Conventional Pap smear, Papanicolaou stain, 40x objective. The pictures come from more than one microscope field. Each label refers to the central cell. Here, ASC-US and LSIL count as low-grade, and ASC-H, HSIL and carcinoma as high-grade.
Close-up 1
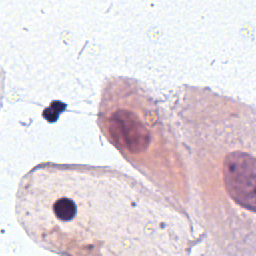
Read as atypical or low-grade squamous change (ASC-US or LSIL).
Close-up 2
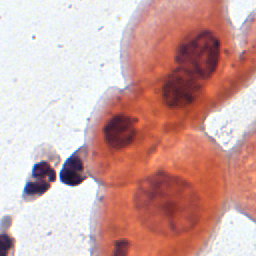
Classified as atypical or low-grade squamous change (ASC-US or LSIL).
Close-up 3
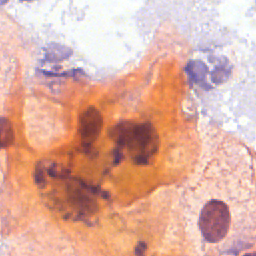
Negative (NILM).
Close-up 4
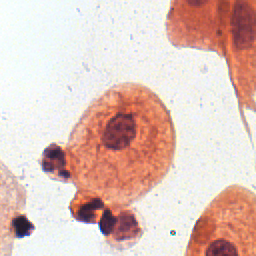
Classified as negative (NILM).
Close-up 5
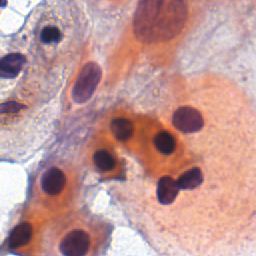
Interpretation: negative (NILM).
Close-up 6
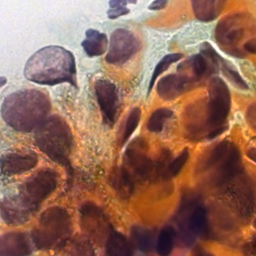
Read as high-grade (ASC-H or worse).
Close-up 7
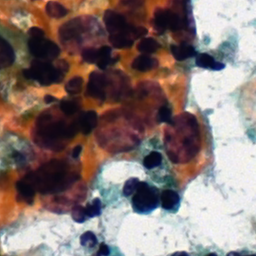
Interpretation: high-grade (ASC-H or worse).
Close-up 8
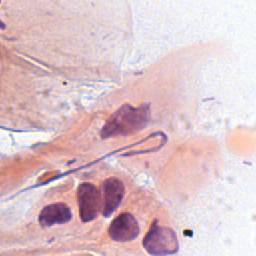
Read as atypical or low-grade squamous change (ASC-US or LSIL).